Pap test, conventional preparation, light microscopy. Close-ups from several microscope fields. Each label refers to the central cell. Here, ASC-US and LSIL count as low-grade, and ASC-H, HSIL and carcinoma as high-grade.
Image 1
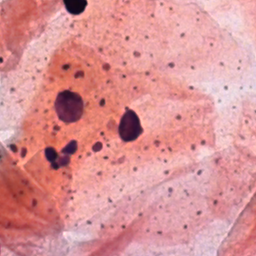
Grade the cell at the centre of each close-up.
Seen here: NILM.
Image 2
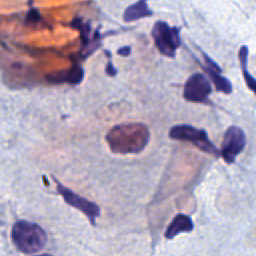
NILM.